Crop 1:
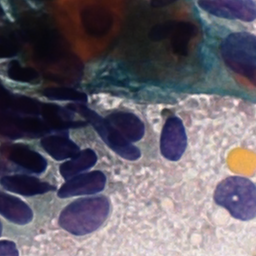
Cervical cytology (conventional smear), Papanicolaou stain.
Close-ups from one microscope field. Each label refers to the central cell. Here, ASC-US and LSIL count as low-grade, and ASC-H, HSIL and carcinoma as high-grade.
High-grade.
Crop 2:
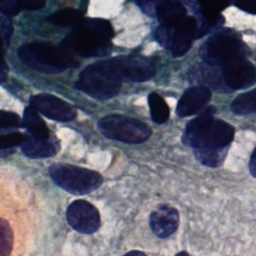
Classified as high-grade.
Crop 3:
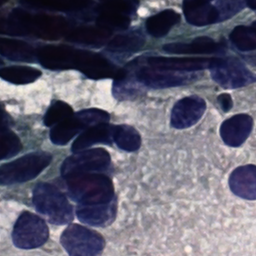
Classified as high-grade.
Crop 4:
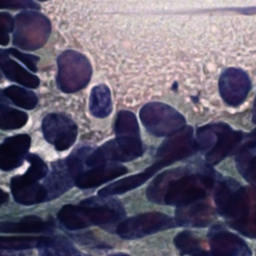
Seen here: high-grade.
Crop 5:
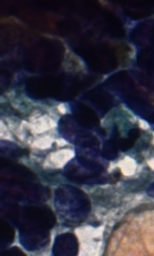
Read as high-grade.
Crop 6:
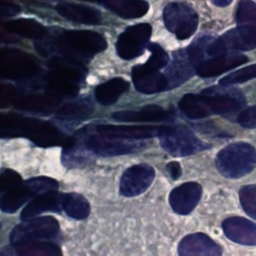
High-grade.